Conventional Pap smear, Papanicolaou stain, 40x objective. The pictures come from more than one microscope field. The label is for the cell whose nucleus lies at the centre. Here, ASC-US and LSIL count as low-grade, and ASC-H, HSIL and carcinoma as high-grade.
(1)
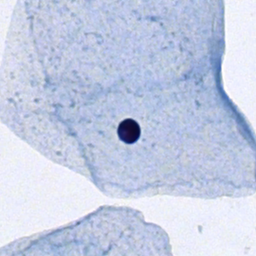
Interpretation: negative (NILM).
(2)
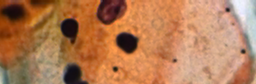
Interpretation: negative (NILM).
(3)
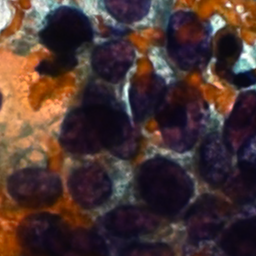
Interpretation: high-grade (ASC-H or worse).
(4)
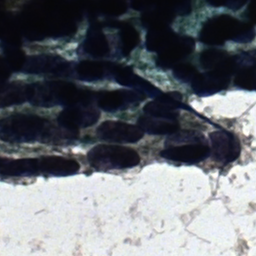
Read as high-grade (ASC-H or worse).
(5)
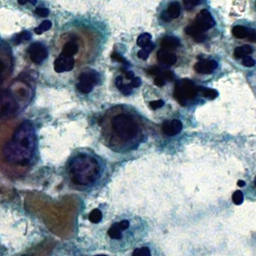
Seen here: high-grade (ASC-H or worse).